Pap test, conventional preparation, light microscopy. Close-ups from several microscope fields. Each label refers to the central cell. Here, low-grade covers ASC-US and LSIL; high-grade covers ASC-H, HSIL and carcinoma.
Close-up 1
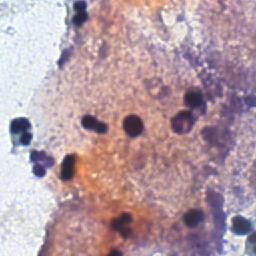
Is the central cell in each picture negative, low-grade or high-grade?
Seen here: negative for intraepithelial lesion or malignancy (NILM).
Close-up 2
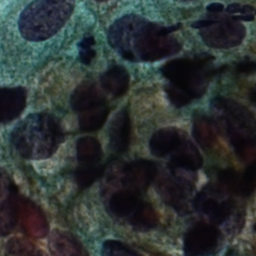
High-grade range, ASC-H to squamous cell carcinoma.
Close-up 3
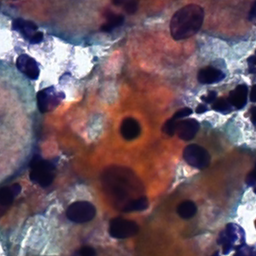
Negative for intraepithelial lesion or malignancy (NILM).